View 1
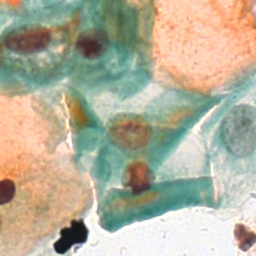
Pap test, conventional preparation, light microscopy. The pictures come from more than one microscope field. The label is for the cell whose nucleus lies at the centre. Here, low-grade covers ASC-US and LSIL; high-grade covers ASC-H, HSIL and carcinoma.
Seen here: NILM.
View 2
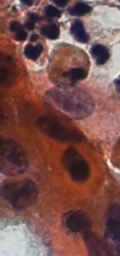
Low-grade (ASC-US or LSIL).
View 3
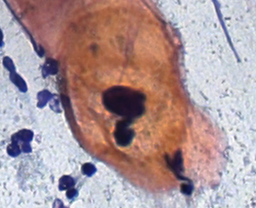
Seen here: low-grade (ASC-US or LSIL).